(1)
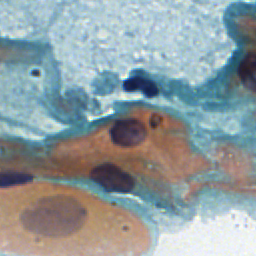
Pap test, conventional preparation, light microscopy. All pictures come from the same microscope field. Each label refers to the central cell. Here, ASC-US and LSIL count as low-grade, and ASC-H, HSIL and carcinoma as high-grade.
Grade: negative for intraepithelial lesion or malignancy (NILM)
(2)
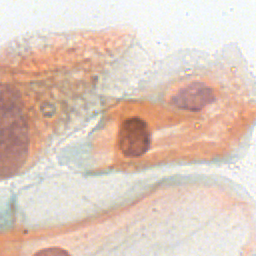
Grade: negative for intraepithelial lesion or malignancy (NILM)
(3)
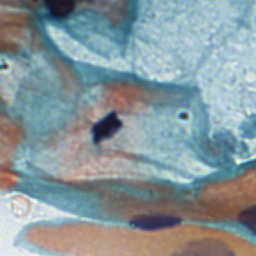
Grade: negative for intraepithelial lesion or malignancy (NILM)
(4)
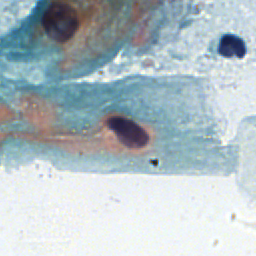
Grade: negative for intraepithelial lesion or malignancy (NILM)
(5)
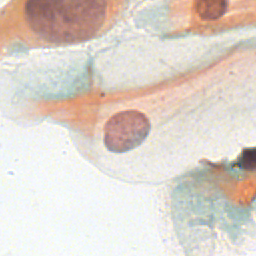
Grade: negative for intraepithelial lesion or malignancy (NILM)